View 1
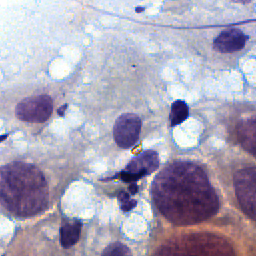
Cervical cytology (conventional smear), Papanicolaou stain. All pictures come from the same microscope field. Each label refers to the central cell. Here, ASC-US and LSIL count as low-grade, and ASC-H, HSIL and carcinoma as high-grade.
{"grade": "NILM"}
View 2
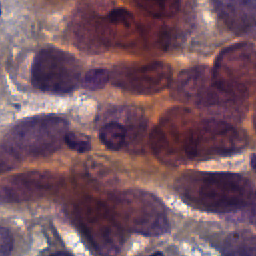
{"grade": "high-grade"}
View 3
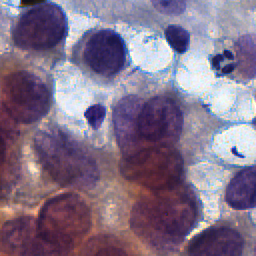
{"grade": "high-grade"}
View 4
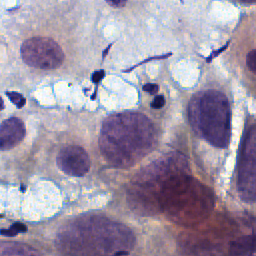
{"grade": "high-grade"}